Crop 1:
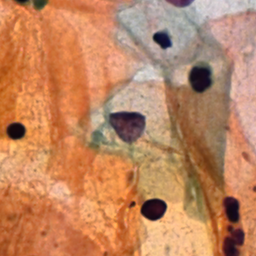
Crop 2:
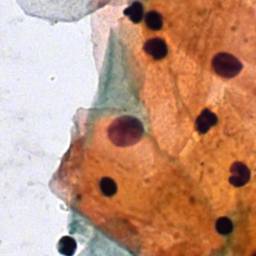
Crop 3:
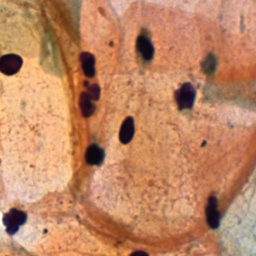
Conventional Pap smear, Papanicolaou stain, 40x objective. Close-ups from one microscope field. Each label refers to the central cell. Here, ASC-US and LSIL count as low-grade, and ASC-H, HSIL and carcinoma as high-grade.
{"crop_1": "NILM", "crop_2": "NILM", "crop_3": "NILM"}